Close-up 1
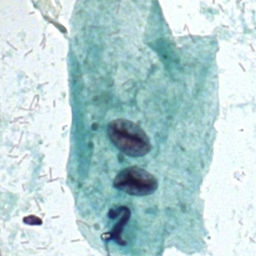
Conventional Pap smear, Papanicolaou stain, 40x objective.
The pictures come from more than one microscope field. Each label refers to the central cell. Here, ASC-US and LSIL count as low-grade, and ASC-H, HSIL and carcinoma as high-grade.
NILM.
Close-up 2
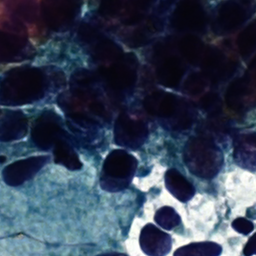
Read as high-grade squamous abnormality (ASC-H, HSIL or carcinoma).
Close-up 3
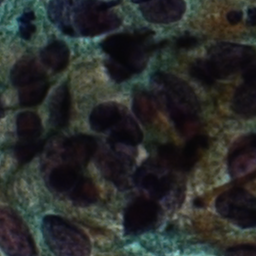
Interpretation: high-grade squamous abnormality (ASC-H, HSIL or carcinoma).
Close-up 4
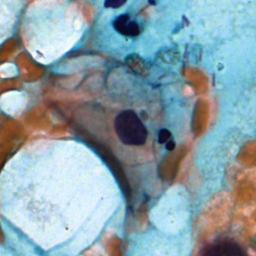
Classified as NILM.